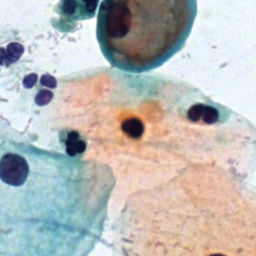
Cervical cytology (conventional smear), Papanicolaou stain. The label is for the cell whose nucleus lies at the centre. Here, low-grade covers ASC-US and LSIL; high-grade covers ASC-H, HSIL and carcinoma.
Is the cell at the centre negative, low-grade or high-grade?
Read as negative for intraepithelial lesion or malignancy (NILM).